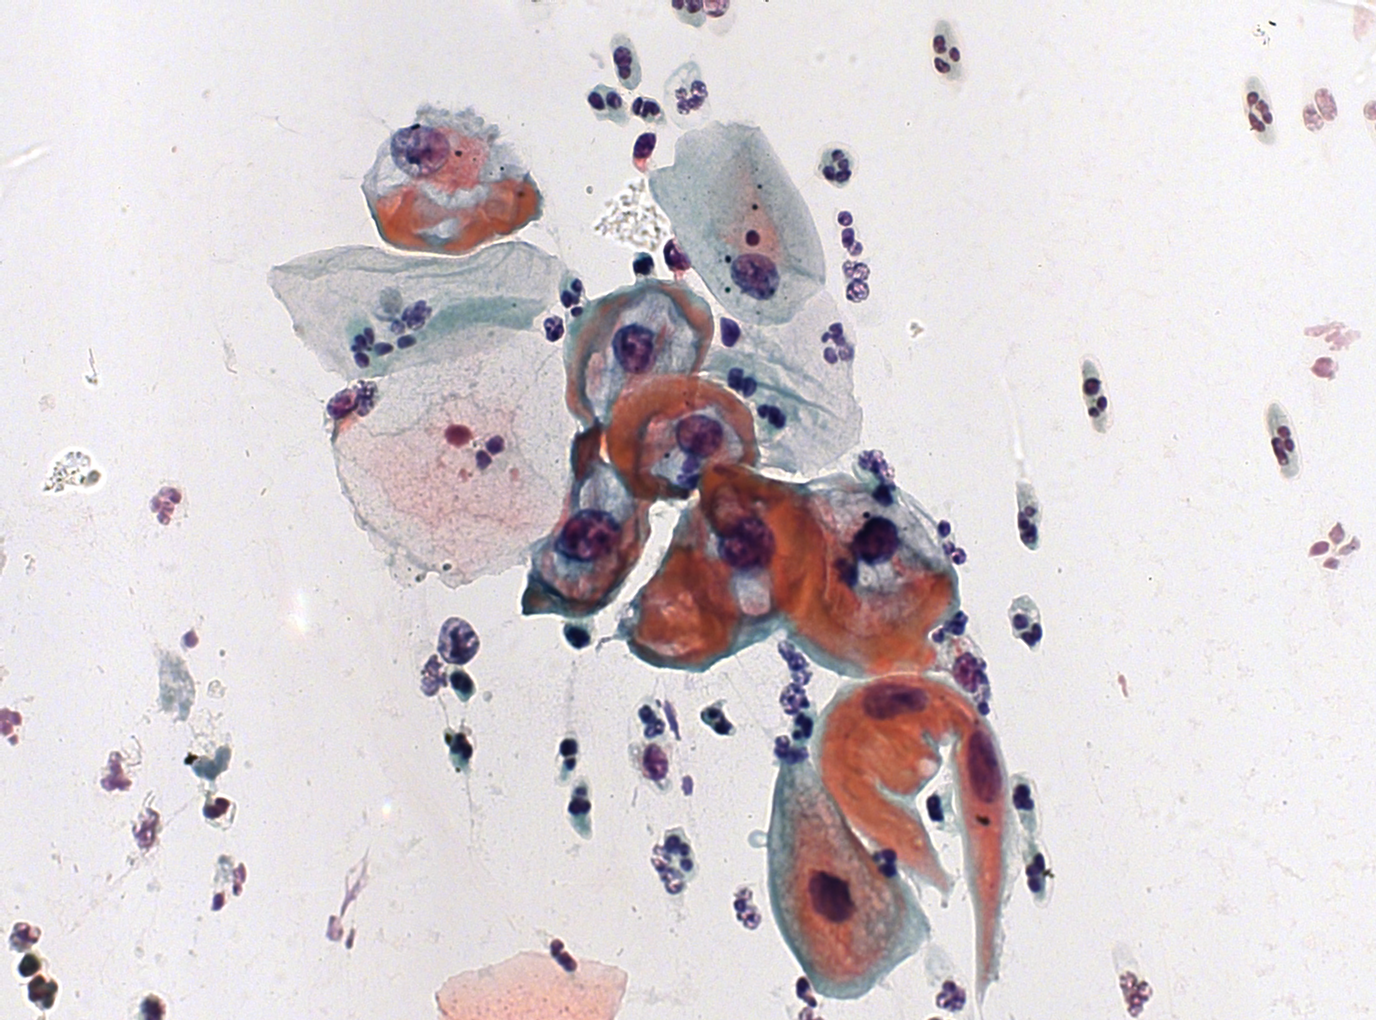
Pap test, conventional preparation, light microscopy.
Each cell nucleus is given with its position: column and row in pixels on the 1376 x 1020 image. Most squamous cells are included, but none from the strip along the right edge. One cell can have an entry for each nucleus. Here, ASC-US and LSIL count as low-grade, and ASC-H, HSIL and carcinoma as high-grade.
Low-grade range, ASC-US to LSIL: column 420, row 152; column 755, row 273; column 637, row 346; column 703, row 436; column 588, row 535; column 883, row 542; column 750, row 545; column 899, row 700; column 987, row 764; column 831, row 896
NILM: column 728, row 331
Highest grade among these cells: low-grade range, ASC-US to LSIL.